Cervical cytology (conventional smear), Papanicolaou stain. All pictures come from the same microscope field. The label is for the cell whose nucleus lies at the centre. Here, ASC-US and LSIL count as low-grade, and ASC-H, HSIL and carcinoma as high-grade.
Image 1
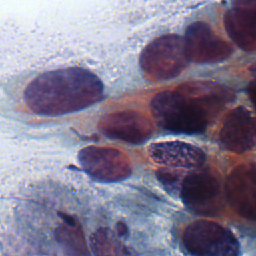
Grade: high-grade range, ASC-H to squamous cell carcinoma
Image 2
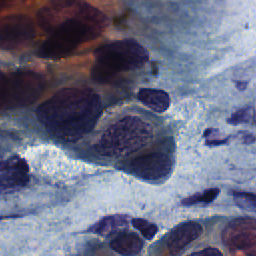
Grade: high-grade range, ASC-H to squamous cell carcinoma